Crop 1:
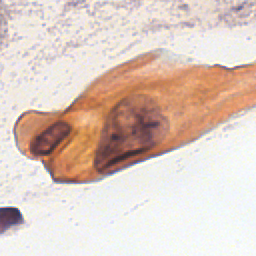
Conventional Pap smear, Papanicolaou stain, 40x objective.
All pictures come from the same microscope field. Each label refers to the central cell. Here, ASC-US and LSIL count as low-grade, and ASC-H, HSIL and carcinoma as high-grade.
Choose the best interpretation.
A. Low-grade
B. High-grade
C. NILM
A. Low-grade
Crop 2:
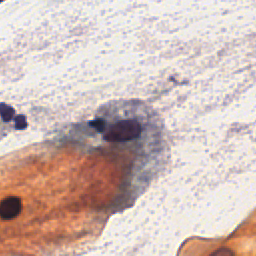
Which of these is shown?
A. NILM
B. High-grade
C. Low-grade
A. NILM